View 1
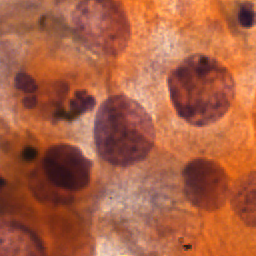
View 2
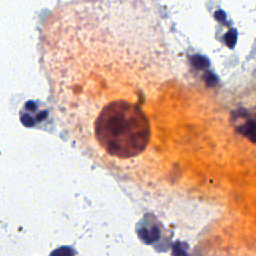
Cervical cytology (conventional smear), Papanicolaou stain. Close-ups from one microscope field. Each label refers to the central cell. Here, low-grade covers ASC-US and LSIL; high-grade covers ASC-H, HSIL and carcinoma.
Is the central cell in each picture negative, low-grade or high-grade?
View 1: low-grade
View 2: low-grade